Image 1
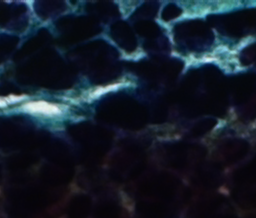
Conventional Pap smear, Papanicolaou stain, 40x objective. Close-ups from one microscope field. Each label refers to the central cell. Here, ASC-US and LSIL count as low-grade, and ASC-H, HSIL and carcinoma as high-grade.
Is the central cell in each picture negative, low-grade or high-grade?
Classified as high-grade squamous abnormality (ASC-H, HSIL or carcinoma).
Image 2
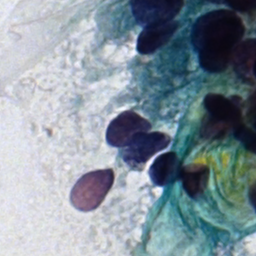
Seen here: high-grade squamous abnormality (ASC-H, HSIL or carcinoma).
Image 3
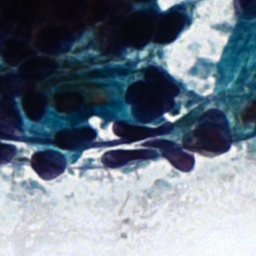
High-grade squamous abnormality (ASC-H, HSIL or carcinoma).
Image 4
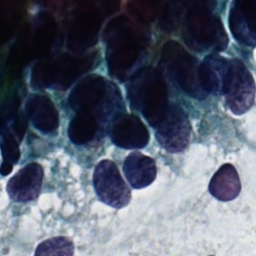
High-grade squamous abnormality (ASC-H, HSIL or carcinoma).
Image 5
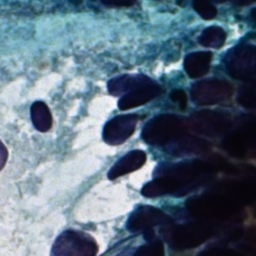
Seen here: high-grade squamous abnormality (ASC-H, HSIL or carcinoma).